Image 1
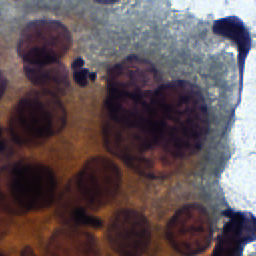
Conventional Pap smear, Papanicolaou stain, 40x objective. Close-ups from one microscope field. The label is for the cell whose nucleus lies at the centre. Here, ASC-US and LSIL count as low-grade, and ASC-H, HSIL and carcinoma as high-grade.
{"grade": "high-grade"}
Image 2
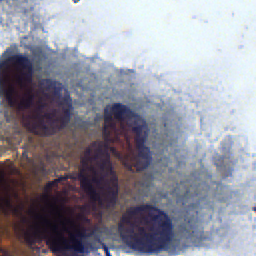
{"grade": "high-grade"}